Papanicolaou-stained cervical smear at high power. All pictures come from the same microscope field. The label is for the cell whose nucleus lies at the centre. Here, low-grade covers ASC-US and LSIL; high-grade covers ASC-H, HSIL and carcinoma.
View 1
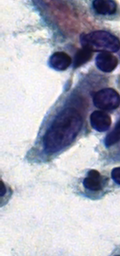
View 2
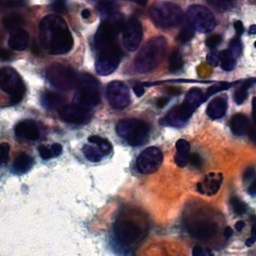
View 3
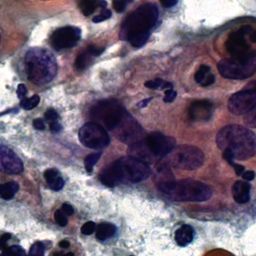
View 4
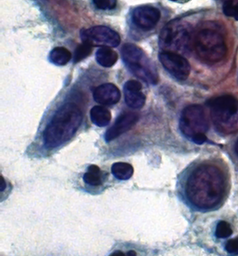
View 1: high-grade (ASC-H or worse)
View 2: high-grade (ASC-H or worse)
View 3: high-grade (ASC-H or worse)
View 4: high-grade (ASC-H or worse)